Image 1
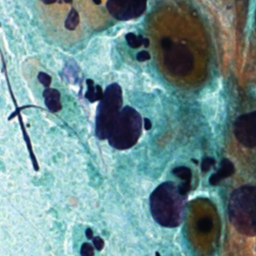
Conventional Pap smear, Papanicolaou stain, 40x objective.
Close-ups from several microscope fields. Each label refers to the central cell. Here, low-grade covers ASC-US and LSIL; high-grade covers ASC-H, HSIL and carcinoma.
Grade: high-grade
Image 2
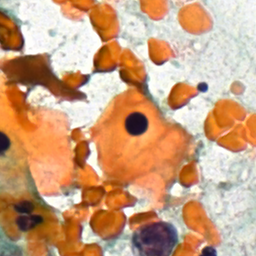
Grade: negative (NILM)
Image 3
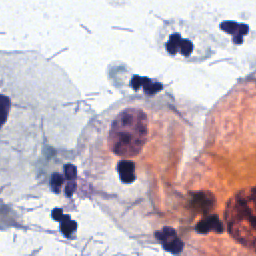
Grade: atypical or low-grade squamous change (ASC-US or LSIL)
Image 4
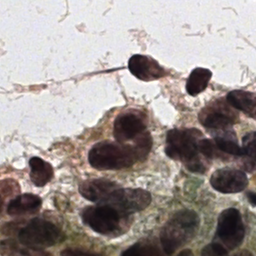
Grade: high-grade
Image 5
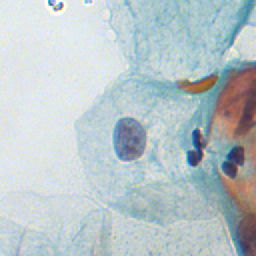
Grade: negative (NILM)